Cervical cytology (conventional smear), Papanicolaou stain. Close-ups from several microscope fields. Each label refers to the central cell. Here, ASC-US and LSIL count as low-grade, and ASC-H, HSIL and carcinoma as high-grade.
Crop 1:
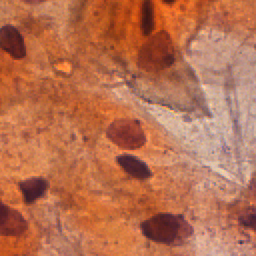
Seen here: negative (NILM).
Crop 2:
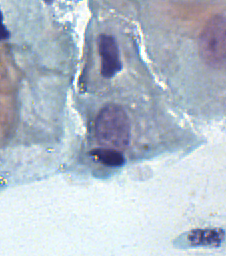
Seen here: negative (NILM).
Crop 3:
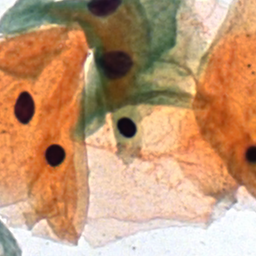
Interpretation: negative (NILM).
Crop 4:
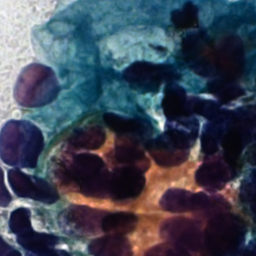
Seen here: high-grade (ASC-H or worse).